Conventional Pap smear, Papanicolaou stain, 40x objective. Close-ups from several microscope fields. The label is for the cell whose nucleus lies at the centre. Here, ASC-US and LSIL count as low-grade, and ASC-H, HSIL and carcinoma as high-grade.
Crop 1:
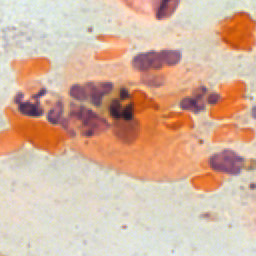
Grade: negative for intraepithelial lesion or malignancy (NILM)
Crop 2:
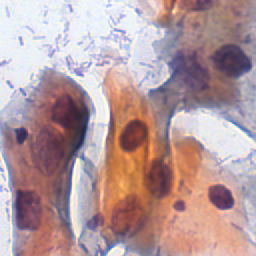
Grade: negative for intraepithelial lesion or malignancy (NILM)
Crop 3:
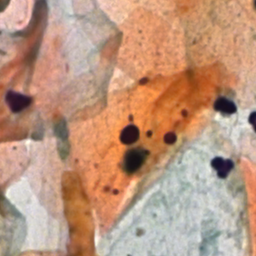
Grade: negative for intraepithelial lesion or malignancy (NILM)
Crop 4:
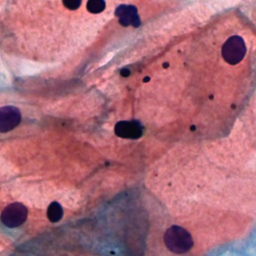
Grade: negative for intraepithelial lesion or malignancy (NILM)
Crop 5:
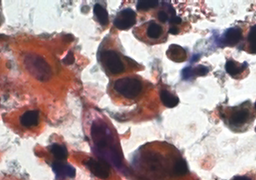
Grade: high-grade
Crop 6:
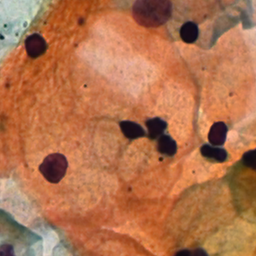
Grade: negative for intraepithelial lesion or malignancy (NILM)